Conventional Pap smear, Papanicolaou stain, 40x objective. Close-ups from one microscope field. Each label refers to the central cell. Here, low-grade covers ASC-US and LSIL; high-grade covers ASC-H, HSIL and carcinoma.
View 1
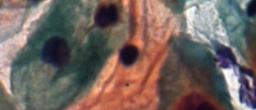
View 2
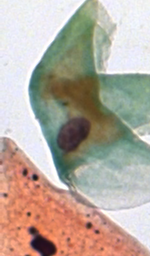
View 1: negative (NILM)
View 2: negative (NILM)